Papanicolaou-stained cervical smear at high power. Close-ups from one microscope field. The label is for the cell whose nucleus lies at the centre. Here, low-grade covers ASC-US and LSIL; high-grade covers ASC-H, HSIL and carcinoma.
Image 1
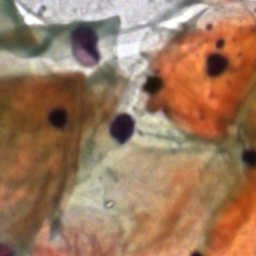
Read as NILM.
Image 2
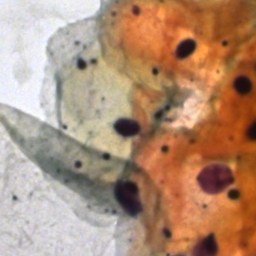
NILM.
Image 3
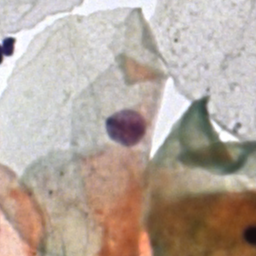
Read as NILM.
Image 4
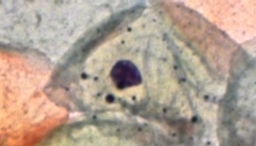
Seen here: NILM.
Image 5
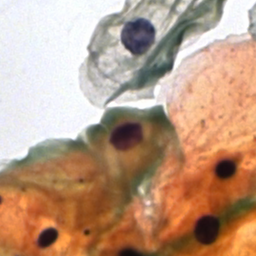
NILM.
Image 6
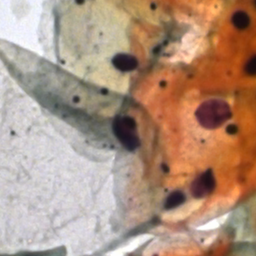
Seen here: NILM.
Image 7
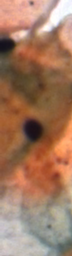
Interpretation: NILM.
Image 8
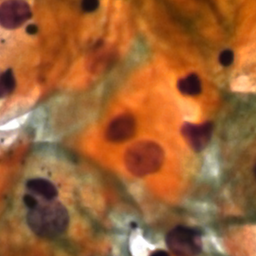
NILM.